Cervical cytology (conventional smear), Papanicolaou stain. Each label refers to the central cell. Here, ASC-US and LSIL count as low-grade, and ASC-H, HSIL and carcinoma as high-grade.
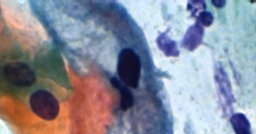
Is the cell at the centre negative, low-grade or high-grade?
Interpretation: NILM.